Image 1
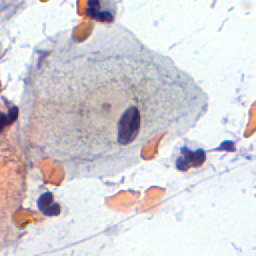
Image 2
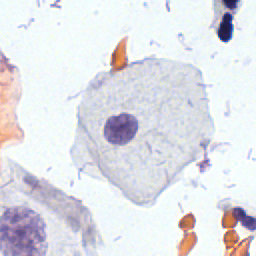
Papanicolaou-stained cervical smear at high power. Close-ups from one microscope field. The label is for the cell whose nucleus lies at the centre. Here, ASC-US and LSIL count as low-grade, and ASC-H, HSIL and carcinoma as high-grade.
Image 1: NILM
Image 2: NILM